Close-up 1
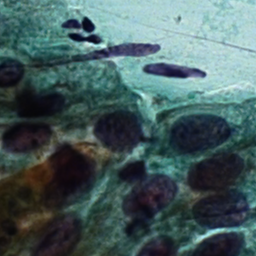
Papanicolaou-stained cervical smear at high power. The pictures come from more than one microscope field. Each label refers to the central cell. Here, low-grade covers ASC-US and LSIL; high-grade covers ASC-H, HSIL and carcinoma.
{"grade": "high-grade"}
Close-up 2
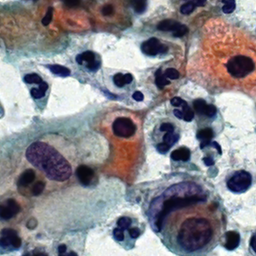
{"grade": "low-grade"}
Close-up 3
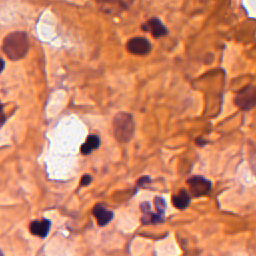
{"grade": "NILM"}
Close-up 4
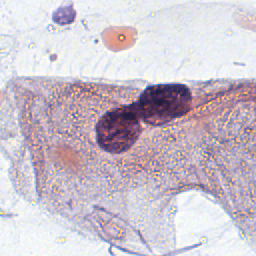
{"grade": "low-grade"}